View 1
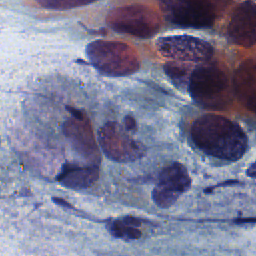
Cervical cytology (conventional smear), Papanicolaou stain.
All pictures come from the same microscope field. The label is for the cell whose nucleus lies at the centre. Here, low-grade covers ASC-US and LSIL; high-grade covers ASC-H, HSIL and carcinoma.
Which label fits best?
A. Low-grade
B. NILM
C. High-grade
C. High-grade
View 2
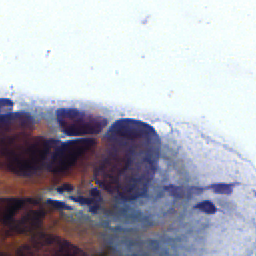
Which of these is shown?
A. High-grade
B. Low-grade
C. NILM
A. High-grade